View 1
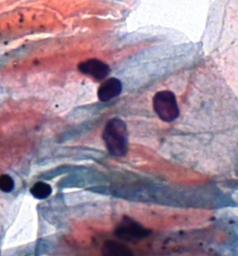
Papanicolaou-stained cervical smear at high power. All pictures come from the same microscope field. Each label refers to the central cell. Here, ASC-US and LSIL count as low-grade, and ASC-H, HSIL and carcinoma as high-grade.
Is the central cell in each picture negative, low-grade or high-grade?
Classified as NILM.
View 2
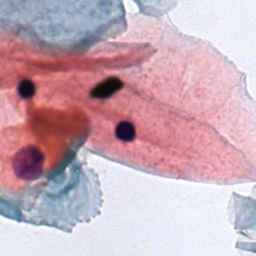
Read as NILM.
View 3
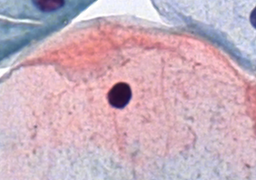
Read as NILM.
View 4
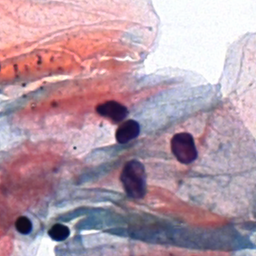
Interpretation: NILM.
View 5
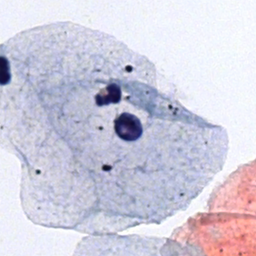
Seen here: NILM.